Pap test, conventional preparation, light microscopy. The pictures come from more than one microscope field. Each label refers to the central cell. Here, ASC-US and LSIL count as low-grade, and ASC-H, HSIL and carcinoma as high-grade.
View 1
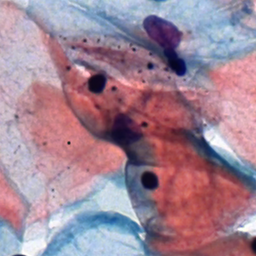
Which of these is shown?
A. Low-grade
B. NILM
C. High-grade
B. NILM
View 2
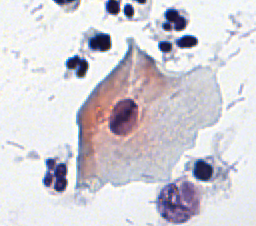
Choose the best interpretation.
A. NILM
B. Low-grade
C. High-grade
A. NILM
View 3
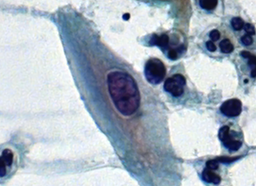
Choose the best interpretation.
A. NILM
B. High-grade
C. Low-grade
C. Low-grade